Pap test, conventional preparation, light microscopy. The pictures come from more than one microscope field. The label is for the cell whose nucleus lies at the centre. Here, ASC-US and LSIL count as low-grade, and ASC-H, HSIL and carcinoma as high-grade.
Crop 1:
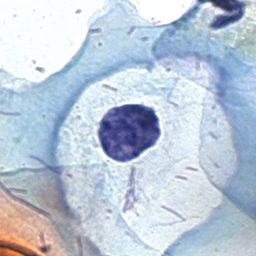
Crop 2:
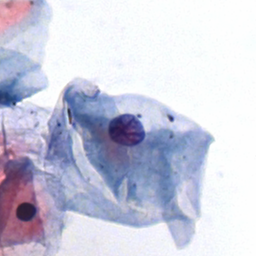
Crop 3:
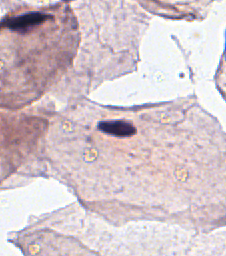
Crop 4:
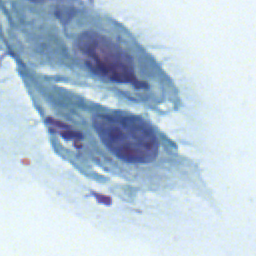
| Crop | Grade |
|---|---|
| 1 | low-grade |
| 2 | NILM |
| 3 | NILM |
| 4 | low-grade |